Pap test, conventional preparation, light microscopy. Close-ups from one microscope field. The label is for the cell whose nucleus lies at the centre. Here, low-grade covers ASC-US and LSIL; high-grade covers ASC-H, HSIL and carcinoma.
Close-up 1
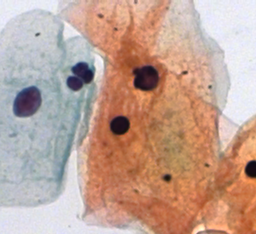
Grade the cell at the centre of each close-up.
Seen here: negative for intraepithelial lesion or malignancy (NILM).
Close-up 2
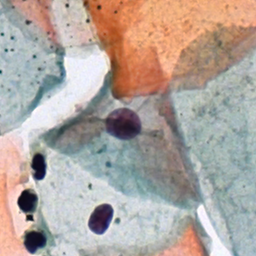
Classified as negative for intraepithelial lesion or malignancy (NILM).
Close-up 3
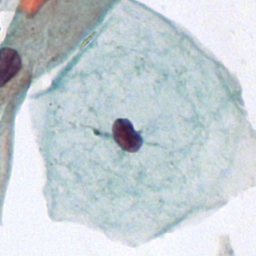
Interpretation: negative for intraepithelial lesion or malignancy (NILM).
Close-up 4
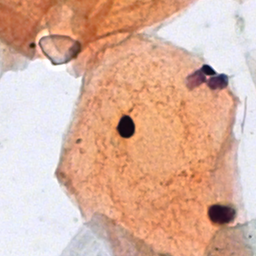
Negative for intraepithelial lesion or malignancy (NILM).
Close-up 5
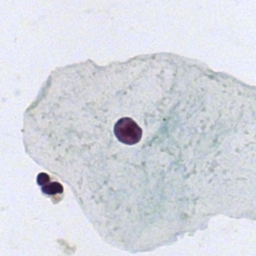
Seen here: negative for intraepithelial lesion or malignancy (NILM).